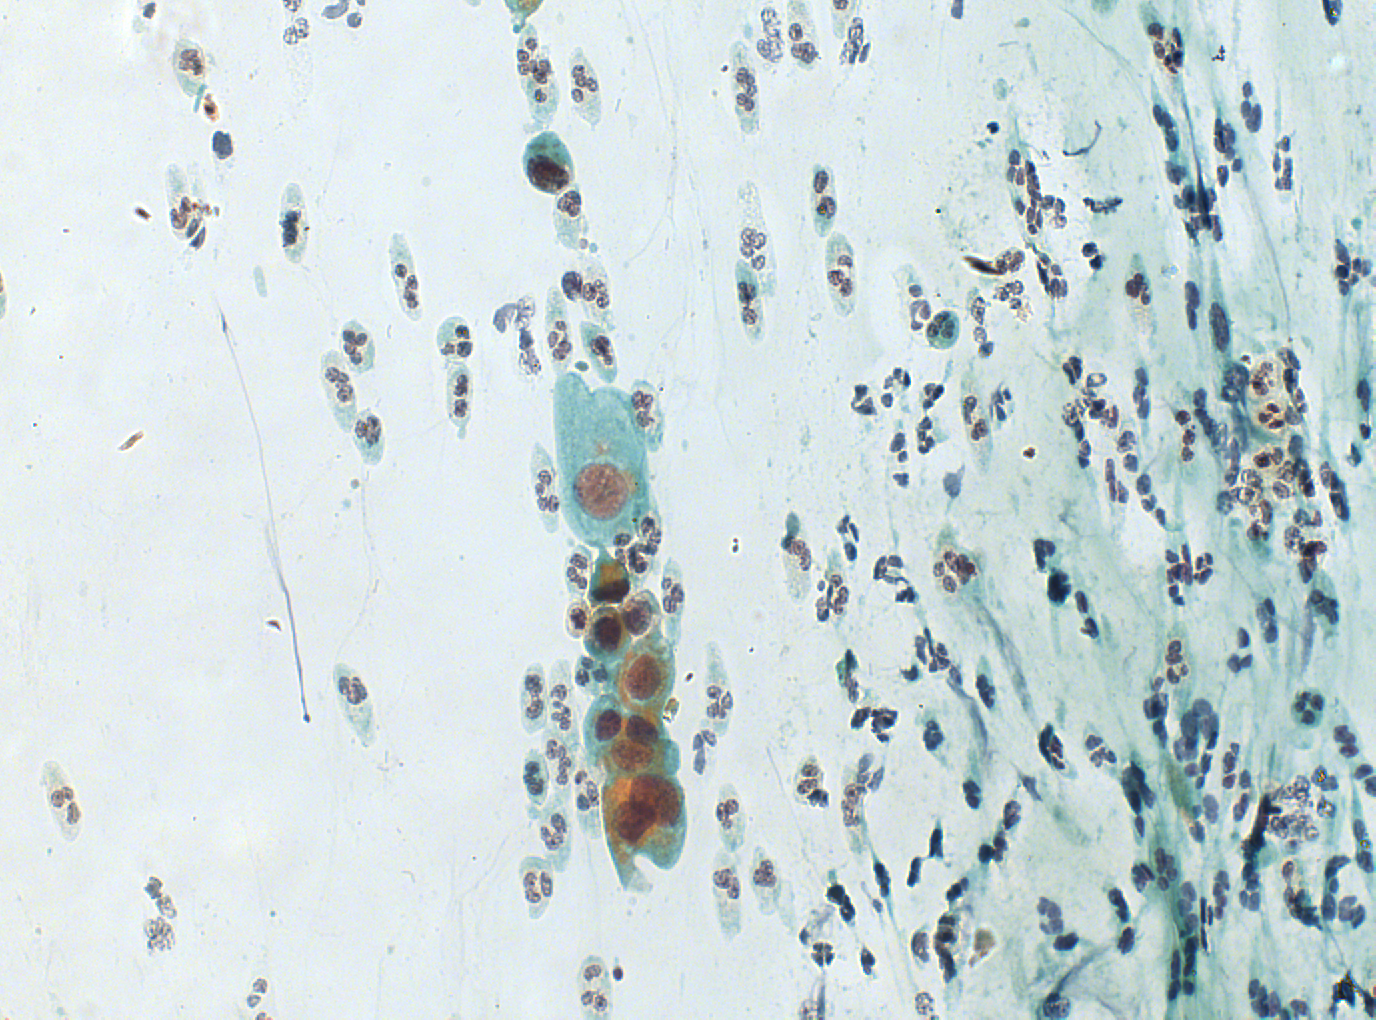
Pap test, conventional preparation, light microscopy.
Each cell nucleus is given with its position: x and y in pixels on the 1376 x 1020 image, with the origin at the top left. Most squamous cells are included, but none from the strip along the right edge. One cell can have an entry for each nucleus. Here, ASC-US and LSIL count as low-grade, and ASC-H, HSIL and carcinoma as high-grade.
High-grade at x=548, y=173
Low-grade at x=603, y=492
High-grade at x=613, y=589
High-grade at x=643, y=621
High-grade at x=604, y=631
High-grade at x=647, y=675
High-grade at x=608, y=721
High-grade at x=648, y=734
High-grade at x=627, y=751
High-grade at x=649, y=800
High-grade at x=633, y=821
Listed nuclei by grade: 10 high-grade and 1 low-grade.
Most severe finding listed: high-grade (ASC-H or worse).